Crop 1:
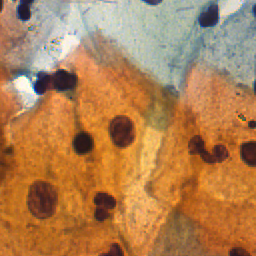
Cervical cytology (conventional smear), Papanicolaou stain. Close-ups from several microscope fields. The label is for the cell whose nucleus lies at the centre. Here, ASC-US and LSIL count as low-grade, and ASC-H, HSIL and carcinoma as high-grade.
Read as negative (NILM).
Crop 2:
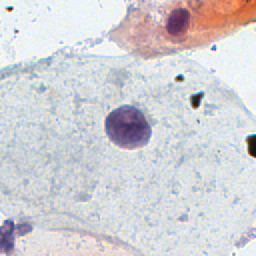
Seen here: negative (NILM).
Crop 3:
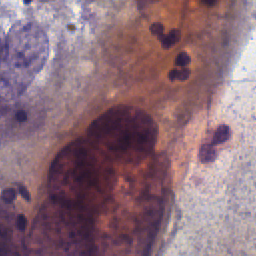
Interpretation: atypical or low-grade squamous change (ASC-US or LSIL).
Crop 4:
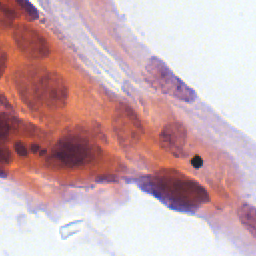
Read as atypical or low-grade squamous change (ASC-US or LSIL).